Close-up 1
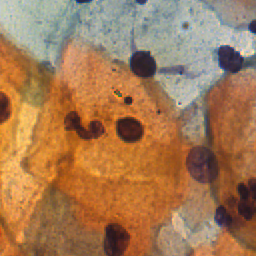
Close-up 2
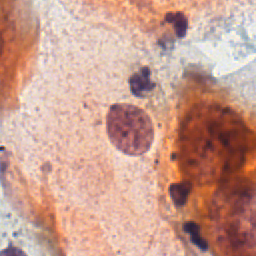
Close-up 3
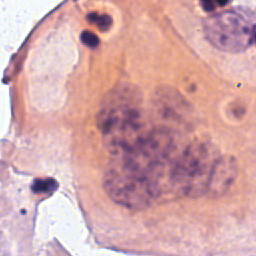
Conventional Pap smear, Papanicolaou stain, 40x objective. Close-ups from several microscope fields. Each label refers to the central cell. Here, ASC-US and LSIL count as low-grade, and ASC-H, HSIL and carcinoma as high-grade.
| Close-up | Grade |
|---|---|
| 1 | negative (NILM) |
| 2 | low-grade range, ASC-US to LSIL |
| 3 | low-grade range, ASC-US to LSIL |